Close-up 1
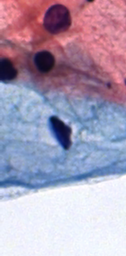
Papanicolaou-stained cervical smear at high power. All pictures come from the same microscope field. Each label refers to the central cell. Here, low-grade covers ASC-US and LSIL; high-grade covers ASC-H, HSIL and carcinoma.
Seen here: negative for intraepithelial lesion or malignancy (NILM).
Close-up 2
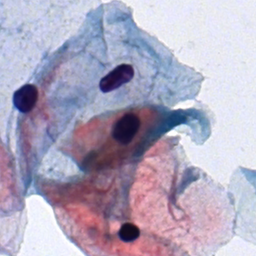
Interpretation: negative for intraepithelial lesion or malignancy (NILM).